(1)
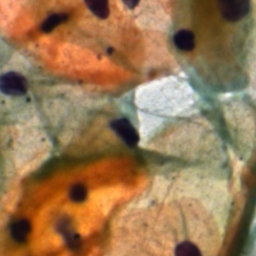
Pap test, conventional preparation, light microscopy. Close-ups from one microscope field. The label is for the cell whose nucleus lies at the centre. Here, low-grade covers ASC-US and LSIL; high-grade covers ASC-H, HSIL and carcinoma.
Grade: negative for intraepithelial lesion or malignancy (NILM)
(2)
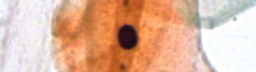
Grade: negative for intraepithelial lesion or malignancy (NILM)